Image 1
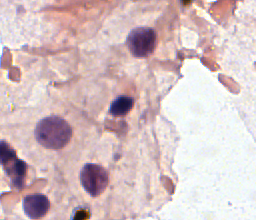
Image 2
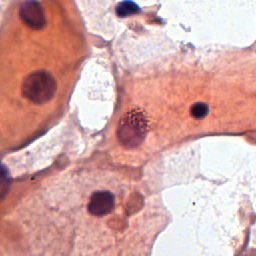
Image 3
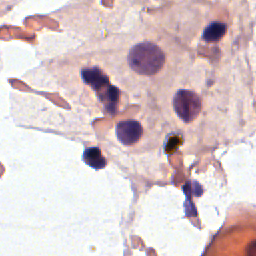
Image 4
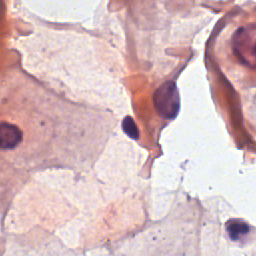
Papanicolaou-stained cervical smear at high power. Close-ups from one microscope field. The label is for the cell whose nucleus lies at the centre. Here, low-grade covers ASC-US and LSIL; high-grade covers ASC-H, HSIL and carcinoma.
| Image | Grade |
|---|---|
| 1 | negative (NILM) |
| 2 | negative (NILM) |
| 3 | negative (NILM) |
| 4 | negative (NILM) |